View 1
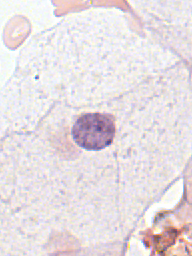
Papanicolaou-stained cervical smear at high power.
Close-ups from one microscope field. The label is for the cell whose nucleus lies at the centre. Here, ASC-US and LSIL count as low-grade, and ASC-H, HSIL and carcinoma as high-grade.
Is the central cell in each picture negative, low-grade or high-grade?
Seen here: negative for intraepithelial lesion or malignancy (NILM).
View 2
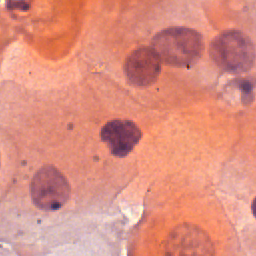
Classified as negative for intraepithelial lesion or malignancy (NILM).
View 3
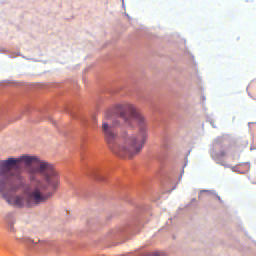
Seen here: low-grade (ASC-US or LSIL).
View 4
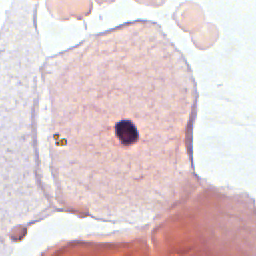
Seen here: negative for intraepithelial lesion or malignancy (NILM).
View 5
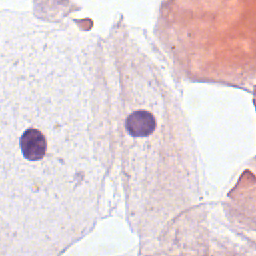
Read as negative for intraepithelial lesion or malignancy (NILM).
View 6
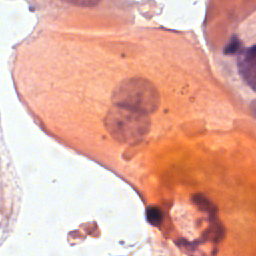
Read as low-grade (ASC-US or LSIL).